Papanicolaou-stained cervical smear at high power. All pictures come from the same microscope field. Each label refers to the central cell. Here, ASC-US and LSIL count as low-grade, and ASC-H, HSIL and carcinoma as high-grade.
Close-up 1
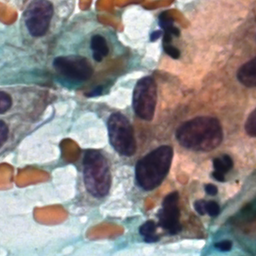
High-grade range, ASC-H to squamous cell carcinoma.
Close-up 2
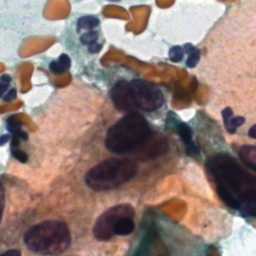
Classified as high-grade range, ASC-H to squamous cell carcinoma.